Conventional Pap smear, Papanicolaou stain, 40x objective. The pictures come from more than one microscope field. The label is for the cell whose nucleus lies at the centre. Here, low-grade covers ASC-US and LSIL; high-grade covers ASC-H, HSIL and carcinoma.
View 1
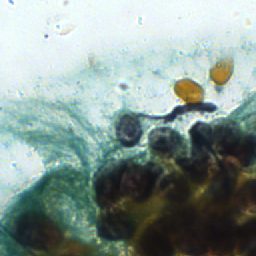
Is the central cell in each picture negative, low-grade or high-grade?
Interpretation: high-grade (ASC-H or worse).
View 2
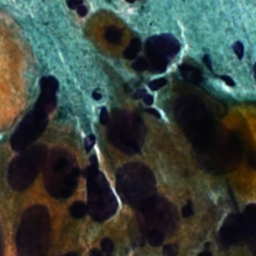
High-grade (ASC-H or worse).
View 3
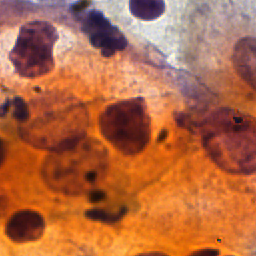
Atypical or low-grade squamous change (ASC-US or LSIL).
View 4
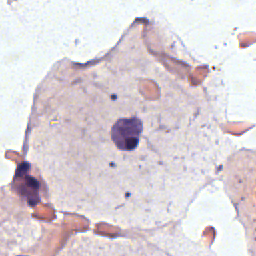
Read as negative (NILM).
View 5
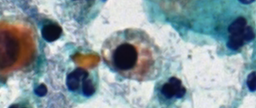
Classified as high-grade (ASC-H or worse).